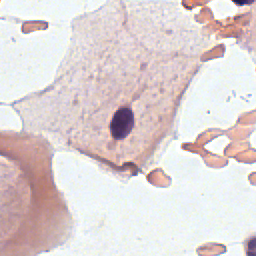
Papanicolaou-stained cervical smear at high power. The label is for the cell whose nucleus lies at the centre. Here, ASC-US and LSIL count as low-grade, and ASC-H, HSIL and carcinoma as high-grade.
{"grade": "NILM"}